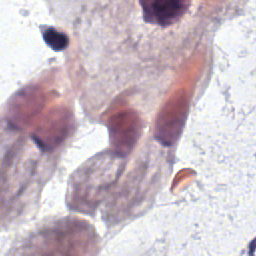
Pap test, conventional preparation, light microscopy.
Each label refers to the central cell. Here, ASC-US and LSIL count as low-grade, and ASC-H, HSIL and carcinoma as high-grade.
Negative (NILM).